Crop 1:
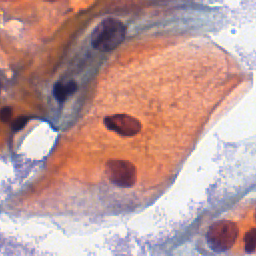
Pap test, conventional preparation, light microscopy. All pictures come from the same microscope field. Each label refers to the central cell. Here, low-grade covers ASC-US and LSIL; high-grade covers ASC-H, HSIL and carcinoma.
Grade: negative for intraepithelial lesion or malignancy (NILM)
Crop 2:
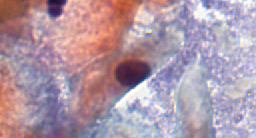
Grade: negative for intraepithelial lesion or malignancy (NILM)
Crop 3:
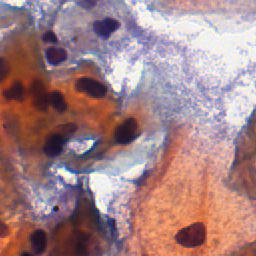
Grade: negative for intraepithelial lesion or malignancy (NILM)